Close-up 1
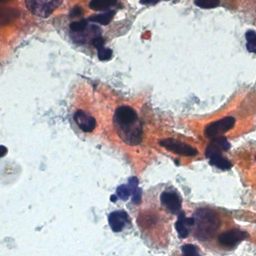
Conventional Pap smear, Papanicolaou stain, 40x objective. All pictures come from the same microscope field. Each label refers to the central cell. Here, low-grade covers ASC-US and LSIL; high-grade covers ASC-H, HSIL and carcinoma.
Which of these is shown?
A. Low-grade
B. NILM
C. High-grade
A. Low-grade
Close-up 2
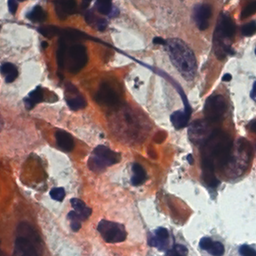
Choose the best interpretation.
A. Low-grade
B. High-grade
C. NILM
A. Low-grade